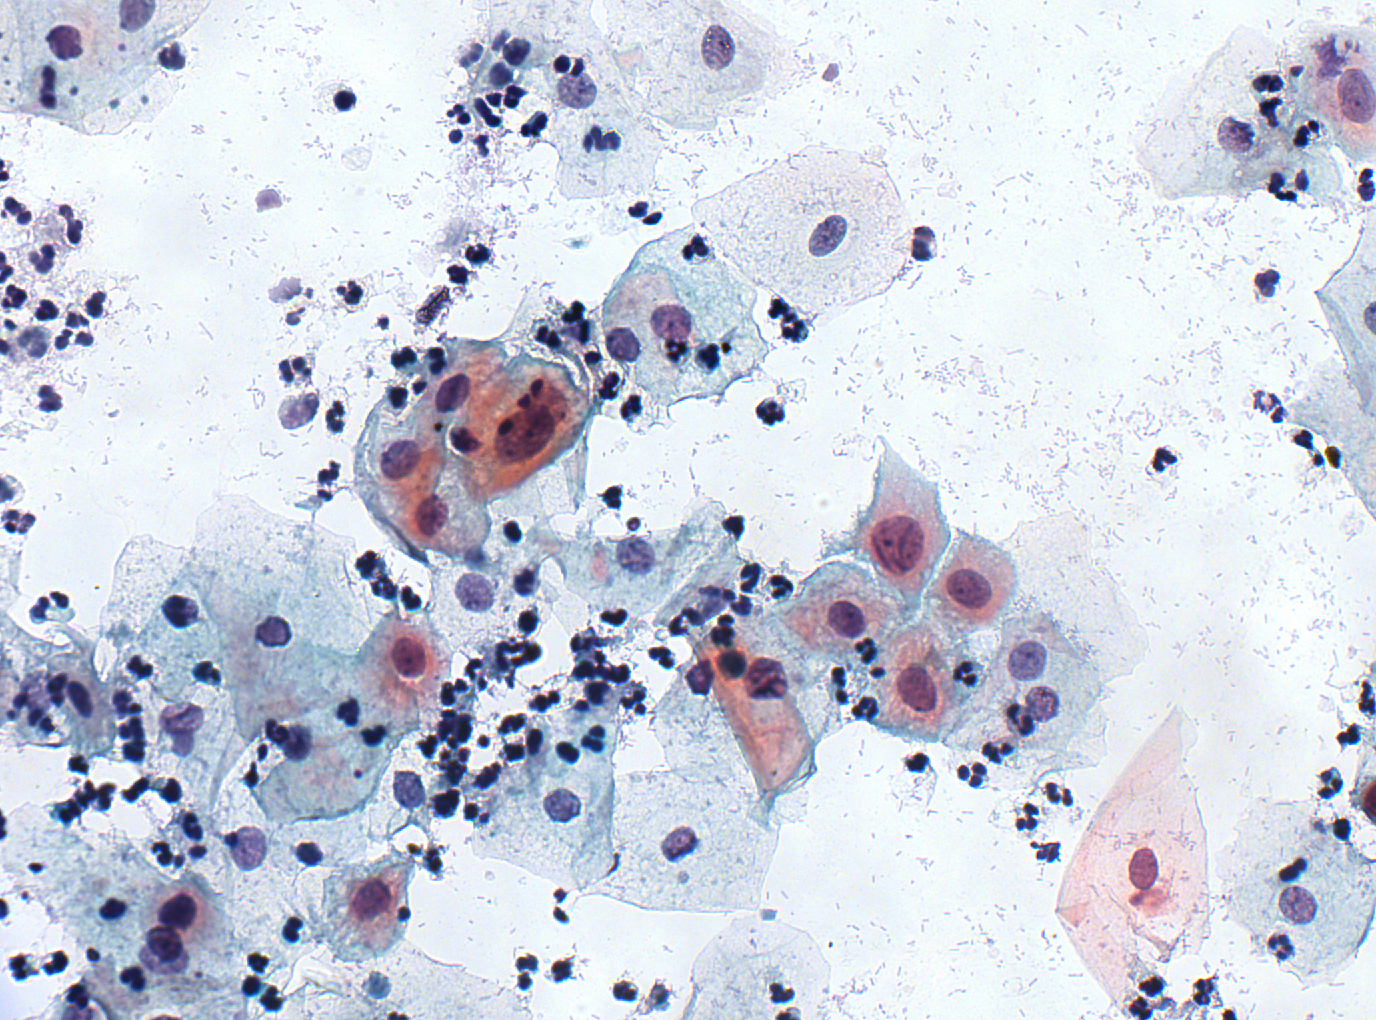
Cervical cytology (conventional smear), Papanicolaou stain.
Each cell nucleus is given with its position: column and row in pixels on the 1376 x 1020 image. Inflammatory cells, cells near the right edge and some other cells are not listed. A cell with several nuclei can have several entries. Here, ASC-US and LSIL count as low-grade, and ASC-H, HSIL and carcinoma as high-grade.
- column 135, row 11: NILM
- column 63, row 44: NILM
- column 722, row 50: NILM
- column 576, row 91: NILM
- column 1238, row 135: NILM
- column 840, row 242: NILM
- column 672, row 322: NILM
- column 629, row 337: NILM
- column 453, row 397: NILM
- column 547, row 407: low-grade
- column 525, row 437: low-grade
- column 401, row 461: NILM
- column 435, row 514: NILM
- column 899, row 536: low-grade
- column 632, row 554: NILM
- column 960, row 588: NILM
- column 468, row 599: NILM
- column 177, row 609: NILM
- column 834, row 612: NILM
- column 278, row 630: NILM
- column 402, row 659: NILM
- column 1037, row 669: NILM
- column 692, row 680: NILM
- column 756, row 681: low-grade
- column 923, row 693: NILM
- column 79, row 700: NILM
- column 185, row 713: NILM
- column 1044, row 713: NILM
- column 287, row 738: NILM
- column 407, row 791: NILM
- column 564, row 801: NILM
- column 678, row 837: NILM
- column 249, row 848: NILM
- column 1149, row 867: NILM
- column 369, row 897: NILM
- column 174, row 905: NILM
- column 170, row 941: NILM
Most severe finding listed: atypical or low-grade squamous change (ASC-US or LSIL).